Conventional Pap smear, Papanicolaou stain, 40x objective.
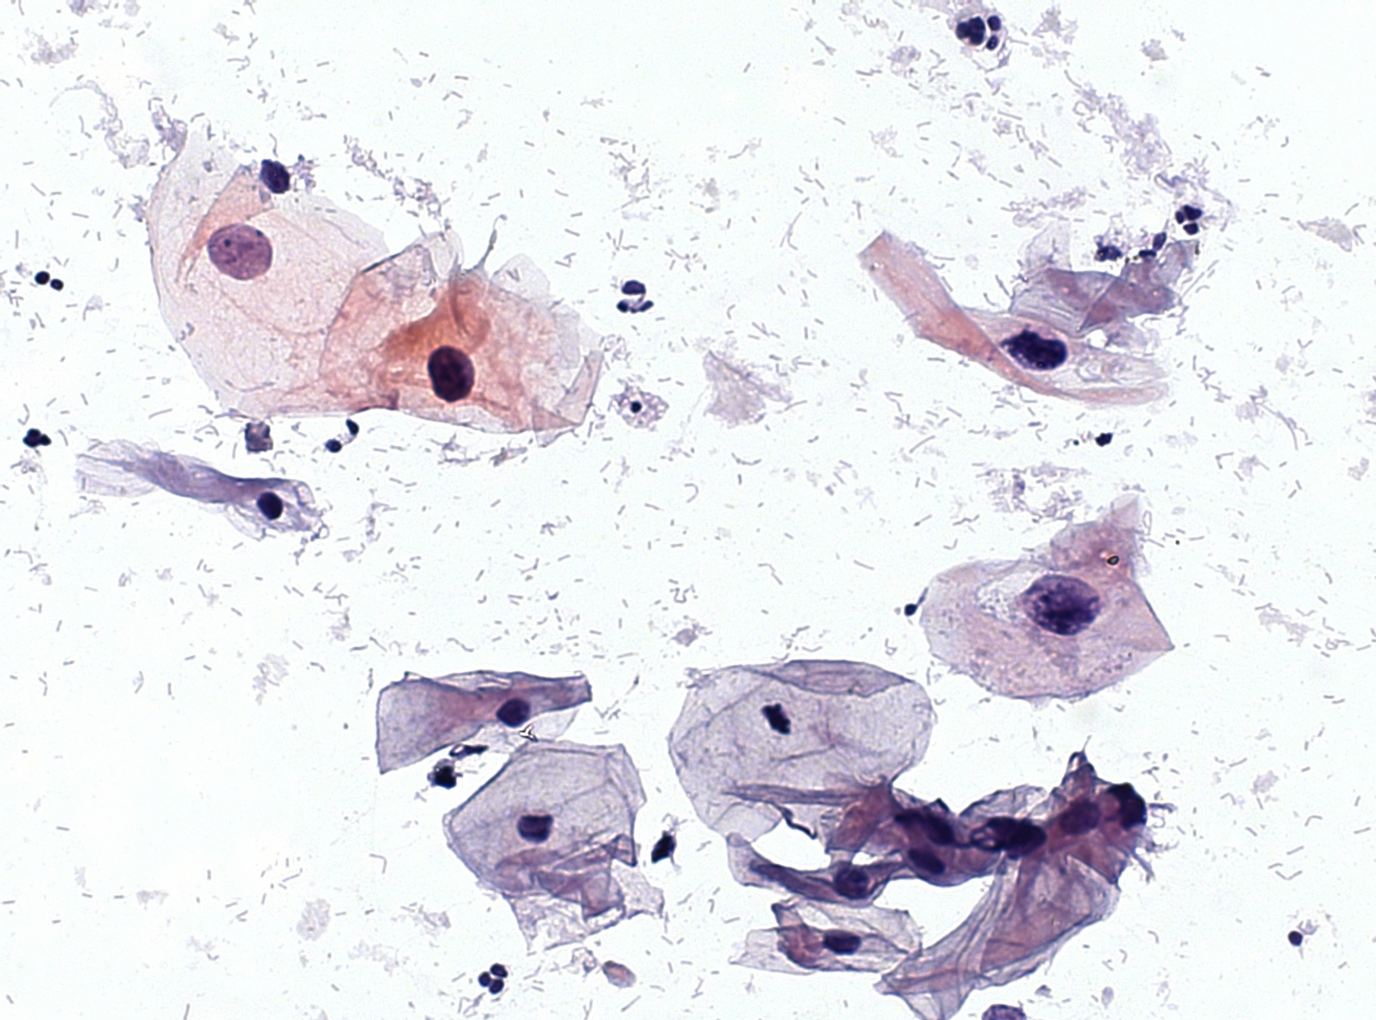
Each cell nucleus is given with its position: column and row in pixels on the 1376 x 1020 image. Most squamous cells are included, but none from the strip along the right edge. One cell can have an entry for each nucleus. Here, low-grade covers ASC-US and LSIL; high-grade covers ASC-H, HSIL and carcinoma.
Low-grade at column 237, row 245
Low-grade at column 1039, row 351
Low-grade at column 449, row 370
NILM at column 270, row 507
Low-grade at column 1063, row 605
NILM at column 503, row 696
NILM at column 783, row 717
NILM at column 1087, row 810
NILM at column 530, row 826
NILM at column 942, row 830
NILM at column 1022, row 838
NILM at column 928, row 861
NILM at column 853, row 881
NILM at column 835, row 941
Most severe finding listed: atypical or low-grade squamous change (ASC-US or LSIL).